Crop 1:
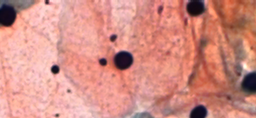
Pap test, conventional preparation, light microscopy.
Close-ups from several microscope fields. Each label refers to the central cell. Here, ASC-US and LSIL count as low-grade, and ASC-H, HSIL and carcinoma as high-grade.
Read as negative (NILM).
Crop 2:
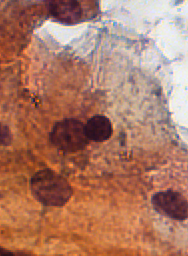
Read as negative (NILM).
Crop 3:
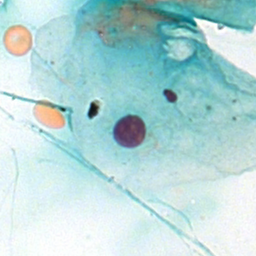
Interpretation: negative (NILM).
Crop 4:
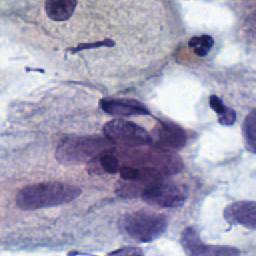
Seen here: negative (NILM).
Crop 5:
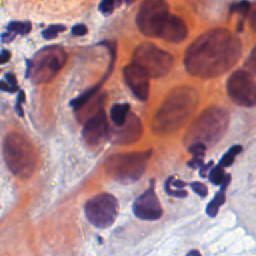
Interpretation: negative (NILM).
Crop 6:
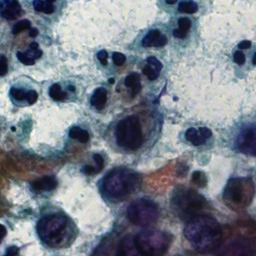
Interpretation: high-grade squamous abnormality (ASC-H, HSIL or carcinoma).